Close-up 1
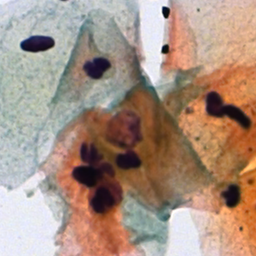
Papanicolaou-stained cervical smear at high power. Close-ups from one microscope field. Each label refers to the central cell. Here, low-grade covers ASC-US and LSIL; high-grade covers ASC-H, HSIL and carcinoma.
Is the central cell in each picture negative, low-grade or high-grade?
Classified as negative for intraepithelial lesion or malignancy (NILM).
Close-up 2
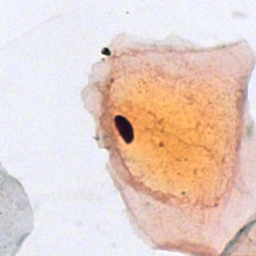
Negative for intraepithelial lesion or malignancy (NILM).
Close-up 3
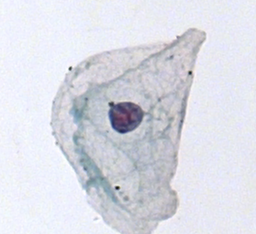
Interpretation: negative for intraepithelial lesion or malignancy (NILM).
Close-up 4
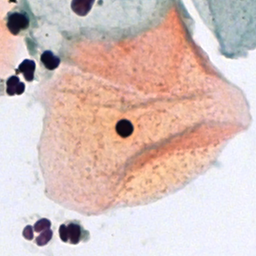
Negative for intraepithelial lesion or malignancy (NILM).
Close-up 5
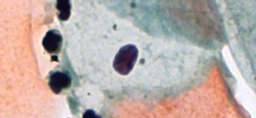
Interpretation: negative for intraepithelial lesion or malignancy (NILM).
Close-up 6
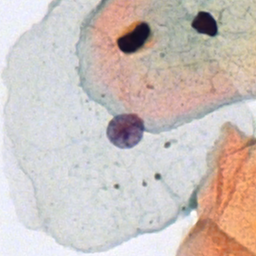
Seen here: negative for intraepithelial lesion or malignancy (NILM).